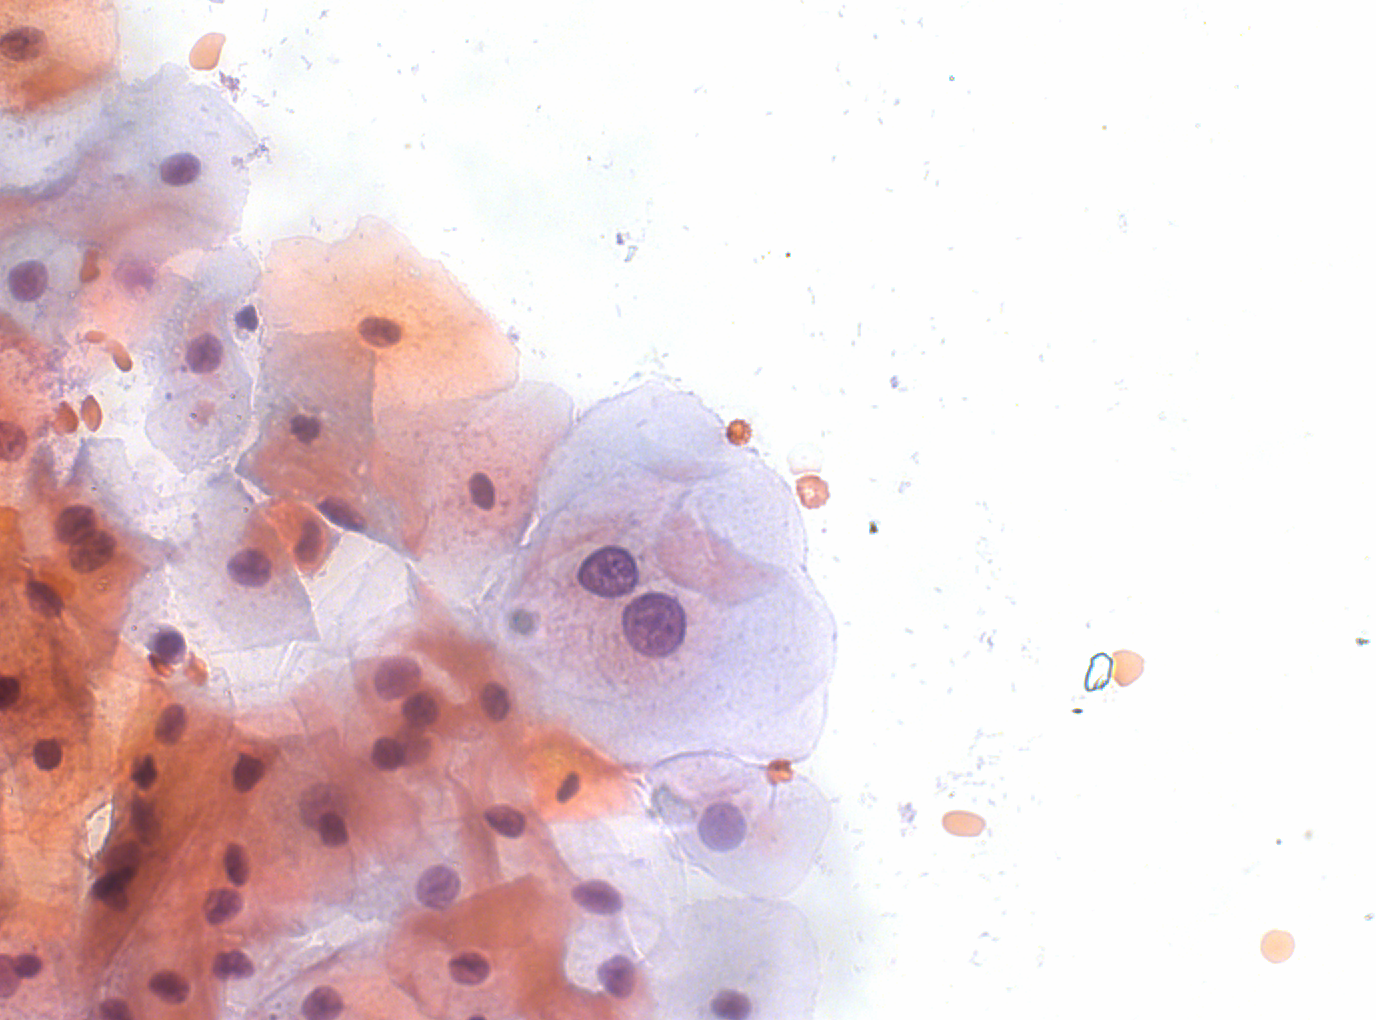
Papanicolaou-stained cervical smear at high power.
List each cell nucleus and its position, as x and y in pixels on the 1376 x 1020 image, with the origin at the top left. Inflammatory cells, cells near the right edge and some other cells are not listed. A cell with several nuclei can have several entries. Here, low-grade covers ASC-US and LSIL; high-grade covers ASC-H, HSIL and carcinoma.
NILM at x=32, y=38
NILM at x=174, y=168
NILM at x=19, y=277
NILM at x=383, y=322
NILM at x=214, y=355
NILM at x=309, y=418
NILM at x=488, y=484
NILM at x=347, y=514
NILM at x=89, y=529
NILM at x=99, y=542
NILM at x=300, y=548
NILM at x=248, y=559
Low-grade at x=613, y=575
NILM at x=48, y=597
Low-grade at x=653, y=623
NILM at x=172, y=637
NILM at x=399, y=672
NILM at x=497, y=689
NILM at x=414, y=702
NILM at x=169, y=722
NILM at x=402, y=744
NILM at x=47, y=752
NILM at x=254, y=771
NILM at x=560, y=790
NILM at x=519, y=815
NILM at x=733, y=815
NILM at x=335, y=827
NILM at x=128, y=852
NILM at x=237, y=869
NILM at x=454, y=882
NILM at x=610, y=891
NILM at x=237, y=895
NILM at x=234, y=960
NILM at x=623, y=961
NILM at x=483, y=962
NILM at x=170, y=972
NILM at x=318, y=997
NILM at x=725, y=1004
Listed nuclei by grade: 36 NILM and 2 low-grade.
Most severe finding listed: low-grade (ASC-US or LSIL).